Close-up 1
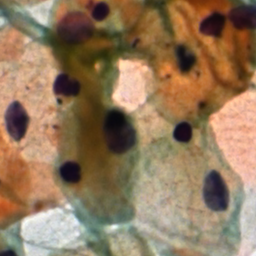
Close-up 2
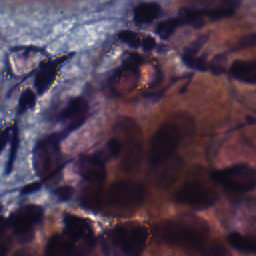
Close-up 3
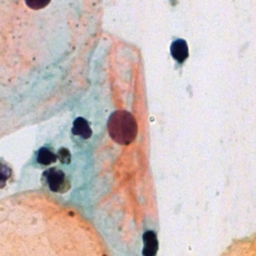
Papanicolaou-stained cervical smear at high power.
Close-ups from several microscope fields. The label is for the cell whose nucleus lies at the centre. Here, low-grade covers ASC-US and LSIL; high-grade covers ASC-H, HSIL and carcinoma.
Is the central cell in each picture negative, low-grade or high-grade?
Close-up 1: negative for intraepithelial lesion or malignancy (NILM)
Close-up 2: negative for intraepithelial lesion or malignancy (NILM)
Close-up 3: negative for intraepithelial lesion or malignancy (NILM)